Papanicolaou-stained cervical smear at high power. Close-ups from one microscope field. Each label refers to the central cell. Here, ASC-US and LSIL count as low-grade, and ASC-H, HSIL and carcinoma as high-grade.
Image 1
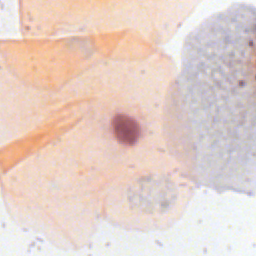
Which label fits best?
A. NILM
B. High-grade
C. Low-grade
A. NILM
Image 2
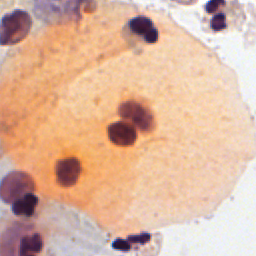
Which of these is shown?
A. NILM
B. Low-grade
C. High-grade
A. NILM